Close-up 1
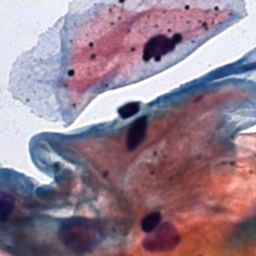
Papanicolaou-stained cervical smear at high power.
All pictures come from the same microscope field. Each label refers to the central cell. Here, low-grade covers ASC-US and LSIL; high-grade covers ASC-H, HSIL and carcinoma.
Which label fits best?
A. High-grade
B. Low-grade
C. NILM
C. NILM
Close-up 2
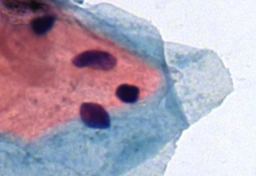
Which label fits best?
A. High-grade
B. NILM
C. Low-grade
B. NILM
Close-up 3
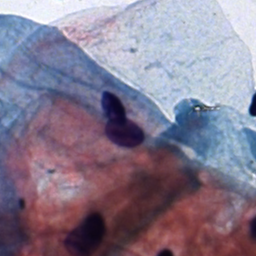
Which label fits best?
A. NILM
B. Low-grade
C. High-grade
A. NILM